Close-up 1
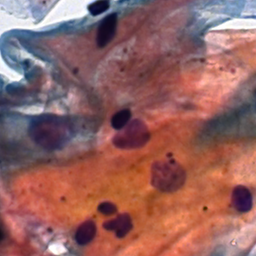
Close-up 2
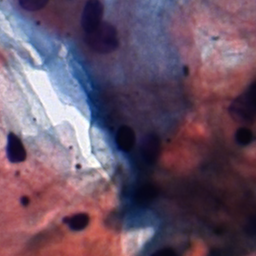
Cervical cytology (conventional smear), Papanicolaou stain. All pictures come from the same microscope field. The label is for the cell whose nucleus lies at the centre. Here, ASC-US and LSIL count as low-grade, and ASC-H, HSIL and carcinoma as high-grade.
{"close-up_1": "NILM", "close-up_2": "NILM"}